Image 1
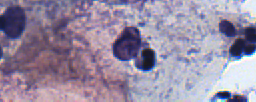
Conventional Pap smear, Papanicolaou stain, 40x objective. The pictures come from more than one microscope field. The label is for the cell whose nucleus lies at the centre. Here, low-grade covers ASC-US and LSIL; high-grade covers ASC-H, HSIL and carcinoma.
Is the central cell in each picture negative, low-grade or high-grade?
Classified as NILM.
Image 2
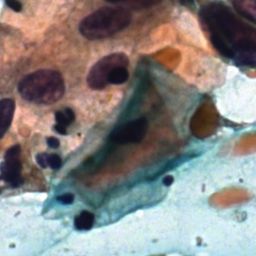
Interpretation: NILM.